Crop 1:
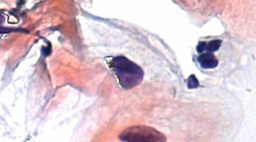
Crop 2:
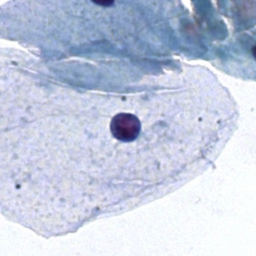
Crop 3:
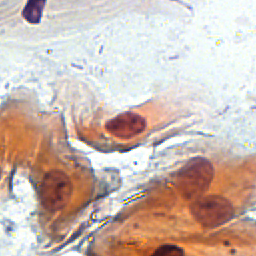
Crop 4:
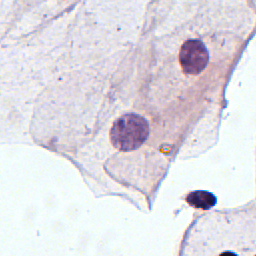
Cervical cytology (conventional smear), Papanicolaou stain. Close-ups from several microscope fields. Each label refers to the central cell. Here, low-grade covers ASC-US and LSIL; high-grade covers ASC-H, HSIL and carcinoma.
Crop 1: negative for intraepithelial lesion or malignancy (NILM)
Crop 2: negative for intraepithelial lesion or malignancy (NILM)
Crop 3: negative for intraepithelial lesion or malignancy (NILM)
Crop 4: negative for intraepithelial lesion or malignancy (NILM)